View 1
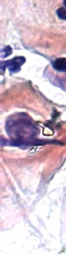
Conventional Pap smear, Papanicolaou stain, 40x objective.
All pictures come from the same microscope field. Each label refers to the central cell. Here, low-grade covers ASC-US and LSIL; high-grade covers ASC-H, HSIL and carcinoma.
{"grade": "NILM"}
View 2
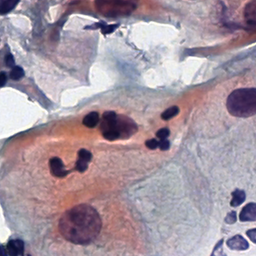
{"grade": "NILM"}
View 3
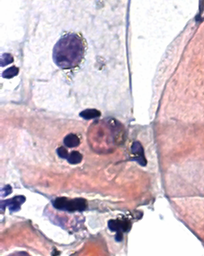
{"grade": "NILM"}
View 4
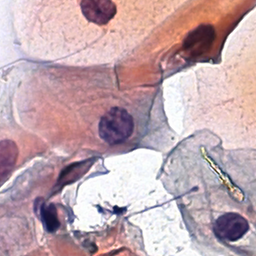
{"grade": "NILM"}
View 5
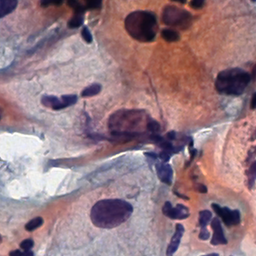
{"grade": "NILM"}
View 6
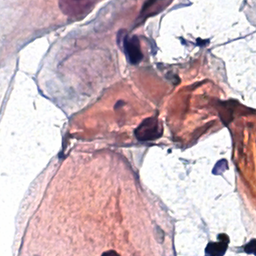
{"grade": "NILM"}
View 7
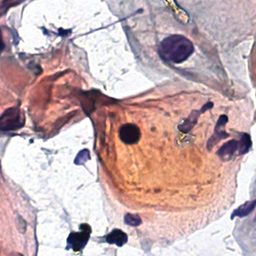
{"grade": "NILM"}
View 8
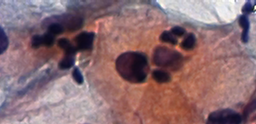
{"grade": "NILM"}